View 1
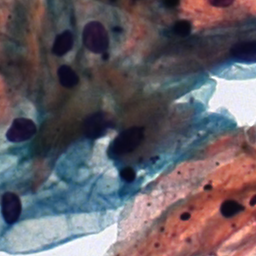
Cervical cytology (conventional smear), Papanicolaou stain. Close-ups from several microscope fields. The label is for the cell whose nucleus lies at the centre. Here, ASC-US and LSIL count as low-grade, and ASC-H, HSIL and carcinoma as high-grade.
Grade: NILM
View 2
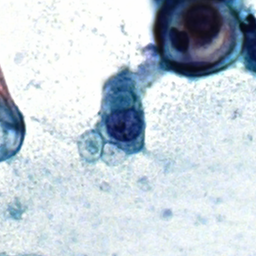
Grade: high-grade range, ASC-H to squamous cell carcinoma
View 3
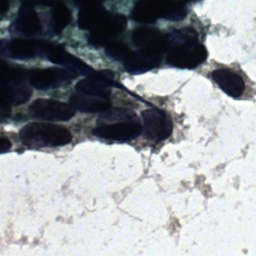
Grade: high-grade range, ASC-H to squamous cell carcinoma
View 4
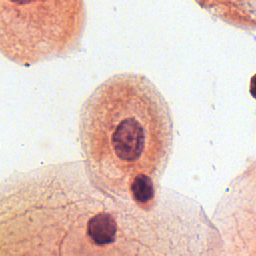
Grade: NILM